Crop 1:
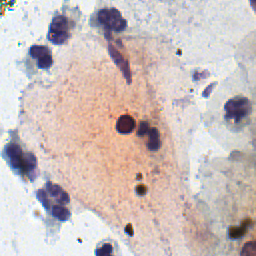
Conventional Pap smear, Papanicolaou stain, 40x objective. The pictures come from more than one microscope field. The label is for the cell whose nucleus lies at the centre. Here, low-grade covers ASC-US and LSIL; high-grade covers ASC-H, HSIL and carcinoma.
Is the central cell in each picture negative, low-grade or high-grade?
Interpretation: negative (NILM).
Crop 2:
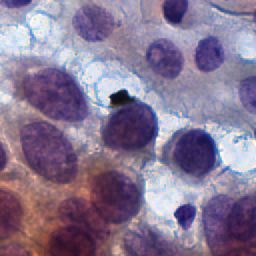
Interpretation: high-grade.